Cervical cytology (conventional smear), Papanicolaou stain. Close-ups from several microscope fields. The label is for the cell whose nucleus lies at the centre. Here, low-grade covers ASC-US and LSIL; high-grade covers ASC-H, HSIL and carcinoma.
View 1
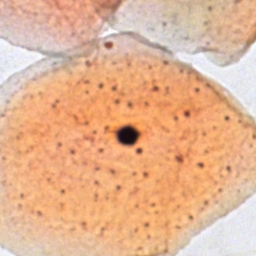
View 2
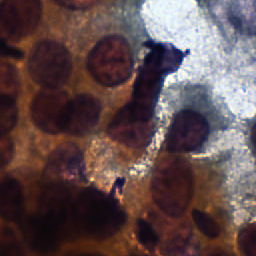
View 1: NILM
View 2: high-grade (ASC-H or worse)